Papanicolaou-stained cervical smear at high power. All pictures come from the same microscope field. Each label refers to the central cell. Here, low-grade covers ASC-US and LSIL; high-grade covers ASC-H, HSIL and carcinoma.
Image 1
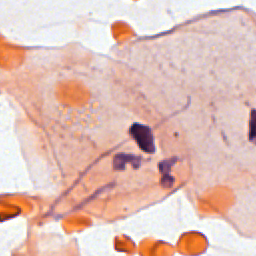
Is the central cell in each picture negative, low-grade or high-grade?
Classified as negative (NILM).
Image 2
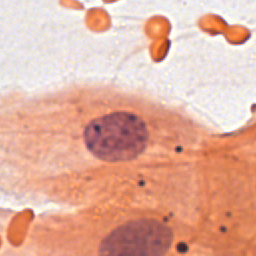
Read as atypical or low-grade squamous change (ASC-US or LSIL).
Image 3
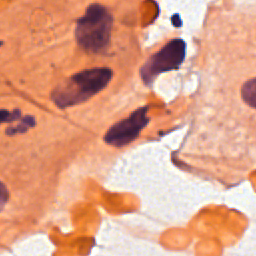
Classified as atypical or low-grade squamous change (ASC-US or LSIL).